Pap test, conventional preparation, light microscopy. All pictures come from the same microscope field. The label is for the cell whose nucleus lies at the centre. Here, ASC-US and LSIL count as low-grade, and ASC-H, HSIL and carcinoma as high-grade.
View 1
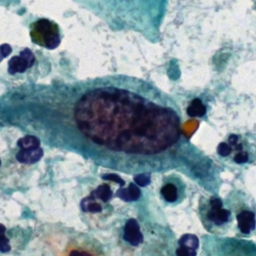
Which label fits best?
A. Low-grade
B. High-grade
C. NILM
B. High-grade
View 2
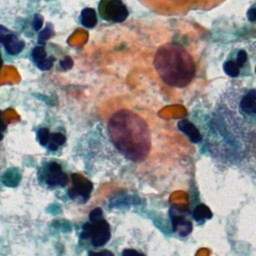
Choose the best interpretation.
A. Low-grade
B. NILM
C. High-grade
A. Low-grade
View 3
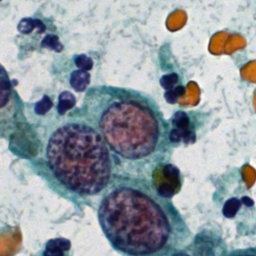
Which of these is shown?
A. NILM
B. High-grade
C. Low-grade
B. High-grade